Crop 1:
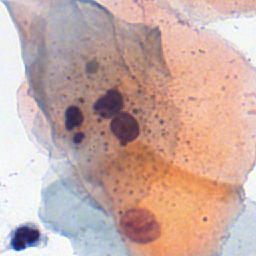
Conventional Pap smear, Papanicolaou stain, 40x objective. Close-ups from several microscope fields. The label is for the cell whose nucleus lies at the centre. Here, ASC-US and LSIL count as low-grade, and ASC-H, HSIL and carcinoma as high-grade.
Read as negative for intraepithelial lesion or malignancy (NILM).
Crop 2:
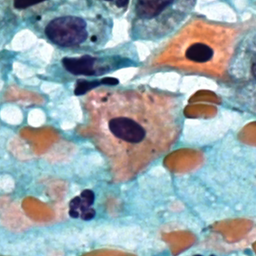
Classified as low-grade range, ASC-US to LSIL.
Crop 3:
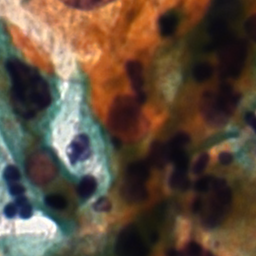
Read as negative for intraepithelial lesion or malignancy (NILM).
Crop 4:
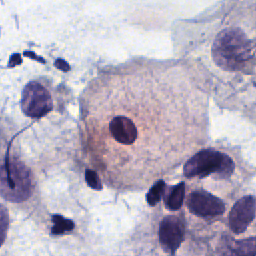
Seen here: negative for intraepithelial lesion or malignancy (NILM).